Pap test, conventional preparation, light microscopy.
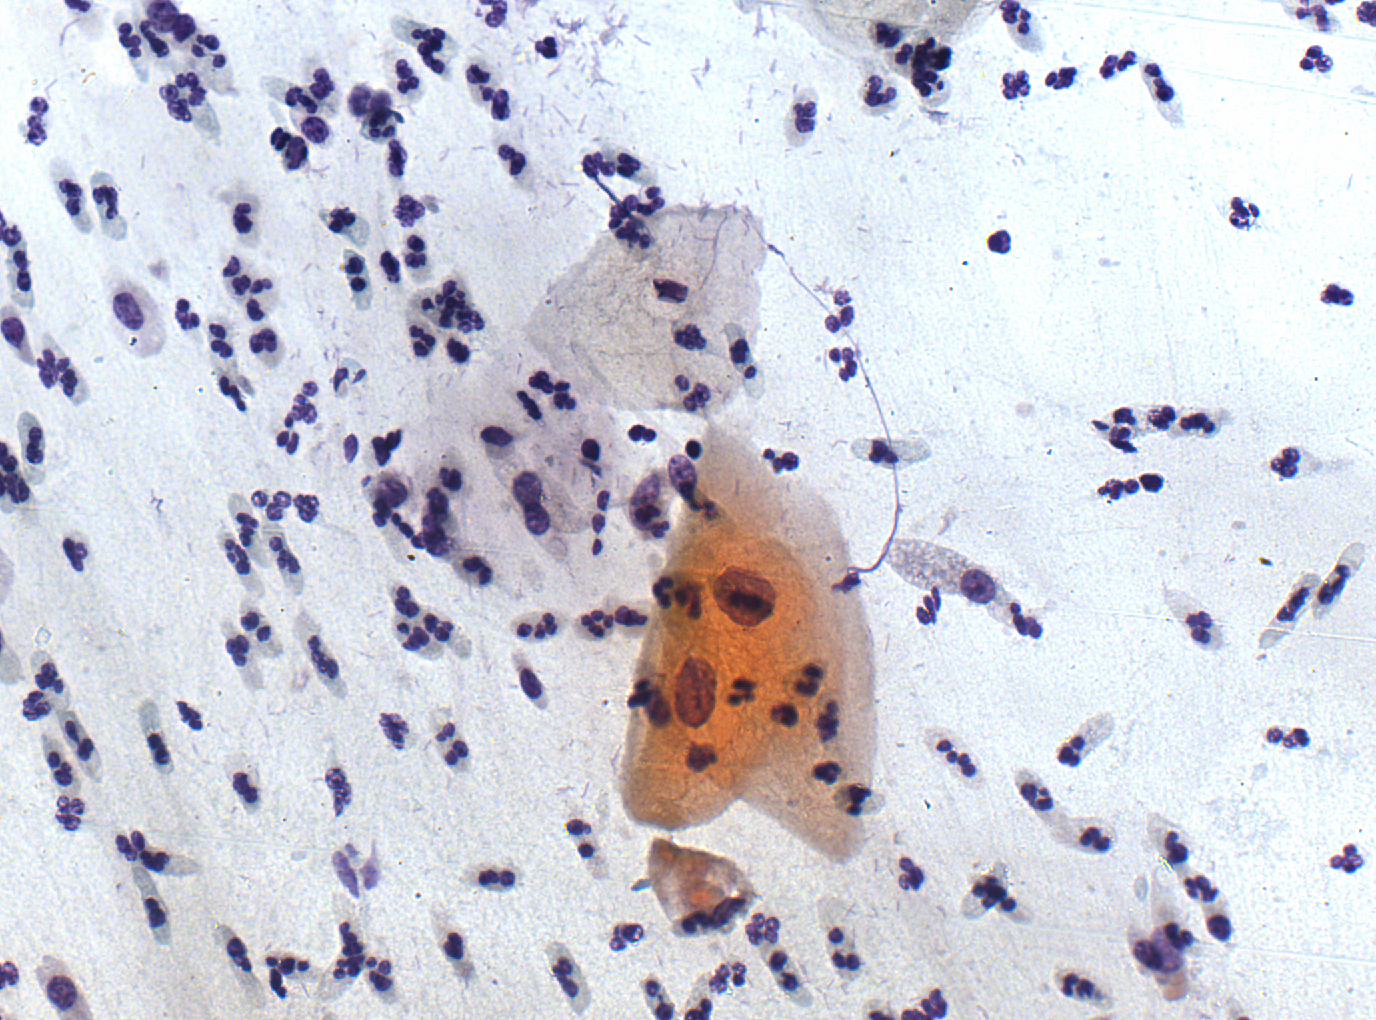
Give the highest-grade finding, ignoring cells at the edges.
Low-grade range, ASC-US to LSIL.
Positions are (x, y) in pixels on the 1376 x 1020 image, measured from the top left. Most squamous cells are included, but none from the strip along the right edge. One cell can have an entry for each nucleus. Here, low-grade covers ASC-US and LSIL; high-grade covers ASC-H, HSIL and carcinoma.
Low-grade range, ASC-US to LSIL: (745, 594); (693, 694)
Negative for intraepithelial lesion or malignancy (NILM): (679, 285); (532, 489); (543, 515); (987, 585)